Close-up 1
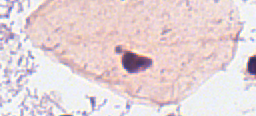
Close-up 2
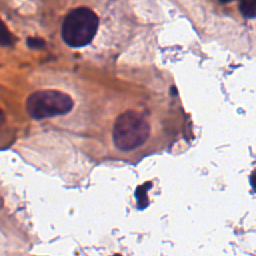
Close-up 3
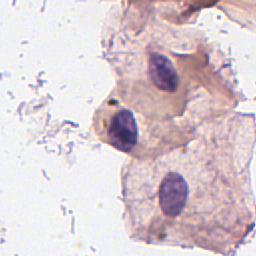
Papanicolaou-stained cervical smear at high power.
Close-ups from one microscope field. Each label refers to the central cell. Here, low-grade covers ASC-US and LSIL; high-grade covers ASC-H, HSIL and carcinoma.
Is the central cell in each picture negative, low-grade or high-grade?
Close-up 1: negative (NILM)
Close-up 2: low-grade
Close-up 3: negative (NILM)